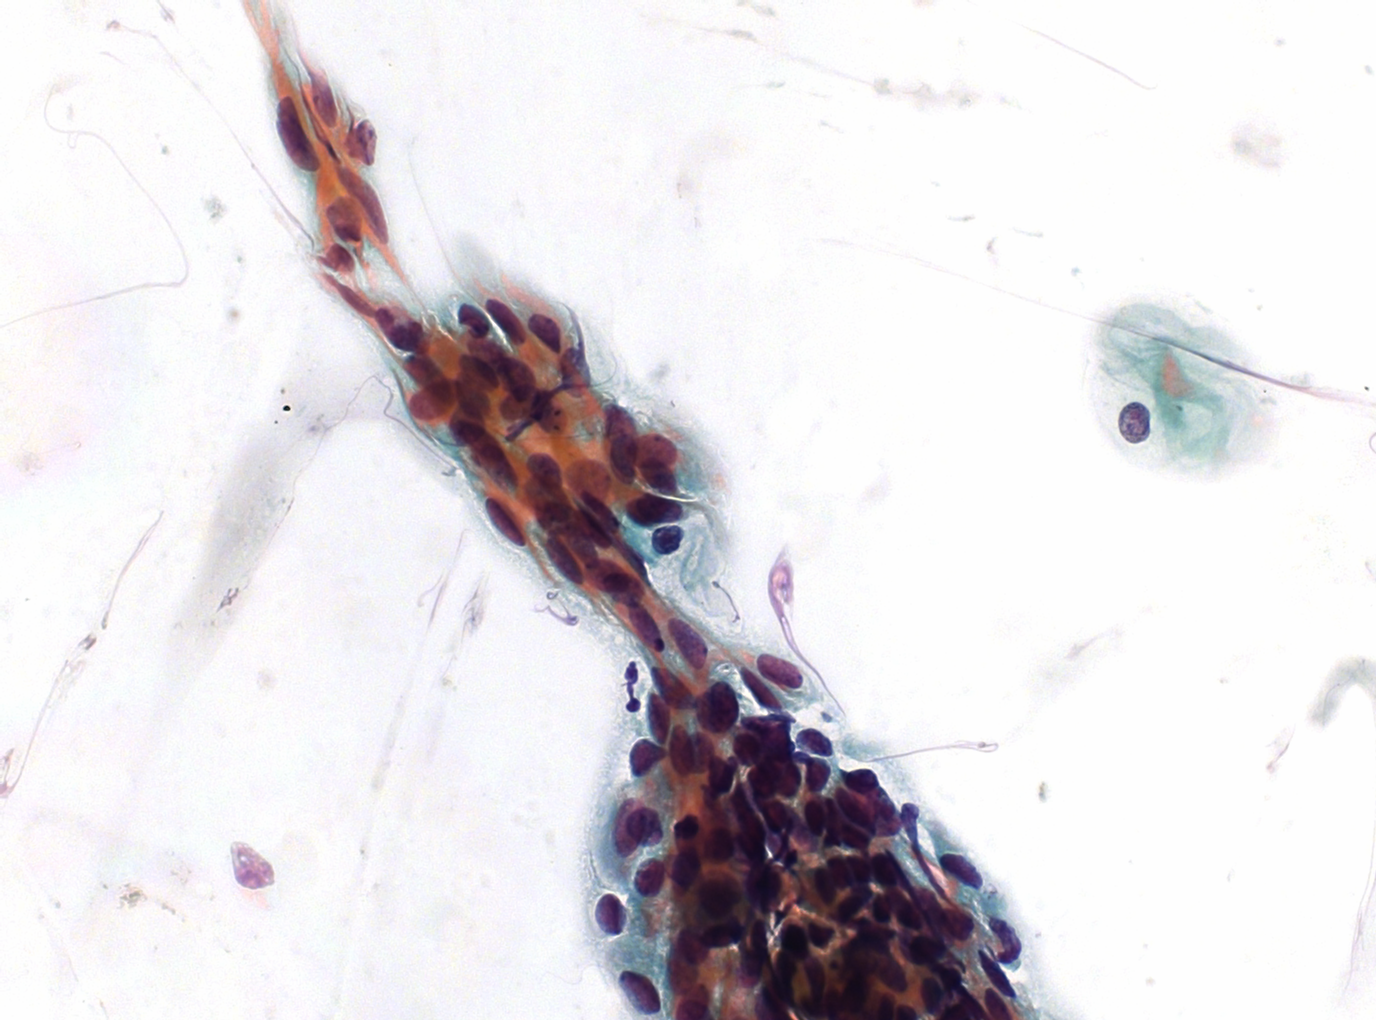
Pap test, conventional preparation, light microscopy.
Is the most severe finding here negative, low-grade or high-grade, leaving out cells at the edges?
High-grade (ASC-H or worse).
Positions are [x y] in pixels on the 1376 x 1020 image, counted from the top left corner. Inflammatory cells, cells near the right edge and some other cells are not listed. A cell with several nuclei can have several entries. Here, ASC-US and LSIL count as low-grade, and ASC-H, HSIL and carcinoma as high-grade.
1. High-grade: [322 101]
2. High-grade: [288 139]
3. High-grade: [363 191]
4. High-grade: [347 214]
5. High-grade: [339 255]
6. High-grade: [354 302]
7. High-grade: [505 314]
8. High-grade: [474 321]
9. High-grade: [540 327]
10. High-grade: [477 367]
11. High-grade: [577 371]
12. High-grade: [419 372]
13. High-grade: [470 392]
14. High-grade: [427 395]
15. NILM: [1139 422]
16. High-grade: [655 447]
17. High-grade: [623 457]
18. High-grade: [499 461]
19. High-grade: [548 470]
20. High-grade: [660 470]
21. High-grade: [547 497]
22. High-grade: [650 507]
23. High-grade: [604 511]
24. High-grade: [505 524]
25. High-grade: [668 534]
26. High-grade: [584 544]
27. High-grade: [565 564]
28. High-grade: [620 584]
29. High-grade: [645 624]
30. High-grade: [690 639]
31. High-grade: [787 672]
32. High-grade: [767 692]
33. High-grade: [672 694]
34. High-grade: [727 711]
35. High-grade: [658 719]
36. High-grade: [815 739]
37. High-grade: [687 744]
38. High-grade: [650 751]
39. High-grade: [823 772]
40. High-grade: [858 780]
41. High-grade: [853 810]
42. High-grade: [650 825]
43. High-grade: [620 827]
44. High-grade: [725 834]
45. High-grade: [957 866]
46. High-grade: [843 870]
47. High-grade: [644 872]
48. High-grade: [862 872]
49. High-grade: [828 885]
50. High-grade: [722 900]
51. High-grade: [855 905]
52. High-grade: [605 910]
53. High-grade: [959 926]
54. High-grade: [733 931]
55. High-grade: [695 944]
56. High-grade: [892 971]
57. High-grade: [815 974]
58. High-grade: [998 977]
59. High-grade: [640 990]
Listed nuclei by grade: 58 high-grade and 1 NILM.